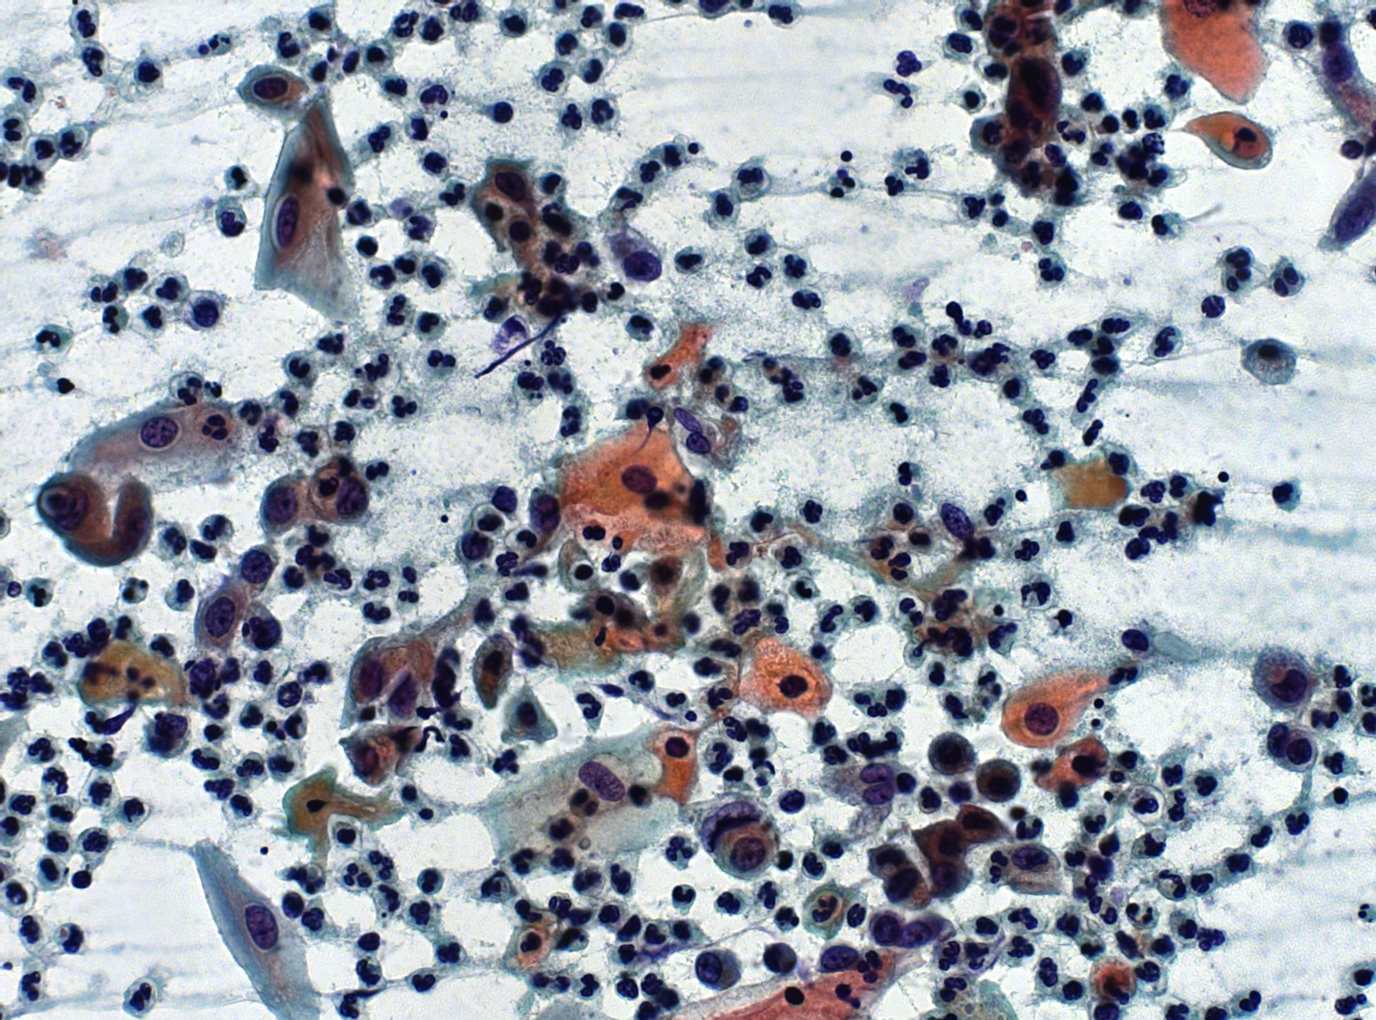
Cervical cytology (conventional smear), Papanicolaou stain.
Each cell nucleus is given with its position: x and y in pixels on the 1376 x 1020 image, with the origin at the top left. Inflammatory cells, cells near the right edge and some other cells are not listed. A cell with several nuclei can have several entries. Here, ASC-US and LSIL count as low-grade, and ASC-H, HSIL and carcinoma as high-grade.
1. High-grade: x=1037, y=82
2. High-grade: x=275, y=87
3. High-grade: x=1022, y=113
4. Low-grade: x=1250, y=132
5. High-grade: x=512, y=185
6. Low-grade: x=288, y=222
7. High-grade: x=645, y=265
8. High-grade: x=688, y=418
9. Low-grade: x=162, y=428
10. High-grade: x=700, y=440
11. NILM: x=637, y=473
12. High-grade: x=347, y=494
13. High-grade: x=283, y=502
14. High-grade: x=77, y=511
15. High-grade: x=548, y=513
16. High-grade: x=960, y=522
17. High-grade: x=137, y=527
18. High-grade: x=258, y=567
19. Low-grade: x=583, y=570
20. High-grade: x=219, y=612
21. High-grade: x=267, y=633
22. High-grade: x=367, y=675
23. Low-grade: x=795, y=682
24. High-grade: x=406, y=706
25. Low-grade: x=1043, y=718
26. Low-grade: x=681, y=748
27. High-grade: x=950, y=750
28. High-grade: x=881, y=770
29. High-grade: x=994, y=778
30. Low-grade: x=602, y=780
31. High-grade: x=882, y=792
32. Low-grade: x=317, y=805
33. High-grade: x=973, y=817
34. High-grade: x=725, y=822
35. High-grade: x=948, y=838
36. High-grade: x=1031, y=857
37. High-grade: x=900, y=882
38. High-grade: x=890, y=923
39. Low-grade: x=266, y=927
40. High-grade: x=917, y=928
41. High-grade: x=843, y=951
42. High-grade: x=709, y=967
43. NILM: x=796, y=996
Most severe finding listed: high-grade range, ASC-H to squamous cell carcinoma.